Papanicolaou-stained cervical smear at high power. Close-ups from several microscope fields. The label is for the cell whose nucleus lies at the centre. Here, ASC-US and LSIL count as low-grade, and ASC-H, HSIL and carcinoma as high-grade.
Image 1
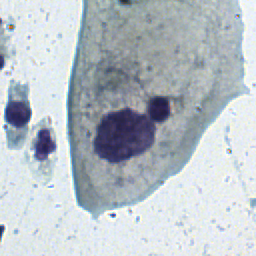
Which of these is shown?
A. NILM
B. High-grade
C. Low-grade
C. Low-grade
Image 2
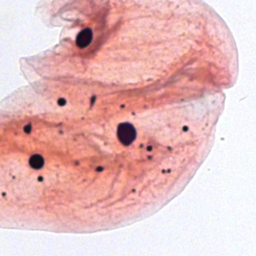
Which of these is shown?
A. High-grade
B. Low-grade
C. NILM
C. NILM
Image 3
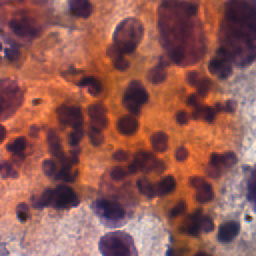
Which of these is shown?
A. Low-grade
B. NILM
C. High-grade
B. NILM